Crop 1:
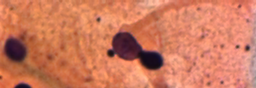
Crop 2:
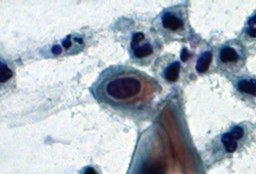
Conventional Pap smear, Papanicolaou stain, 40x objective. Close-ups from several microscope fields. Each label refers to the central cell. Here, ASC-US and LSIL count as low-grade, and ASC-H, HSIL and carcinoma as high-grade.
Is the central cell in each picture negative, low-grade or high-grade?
Crop 1: NILM
Crop 2: high-grade squamous abnormality (ASC-H, HSIL or carcinoma)